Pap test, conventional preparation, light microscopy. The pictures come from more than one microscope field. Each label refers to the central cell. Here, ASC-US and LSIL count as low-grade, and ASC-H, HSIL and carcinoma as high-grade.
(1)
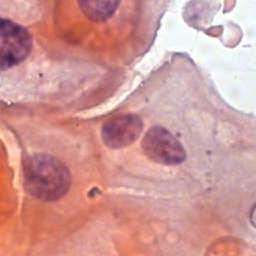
Classified as low-grade range, ASC-US to LSIL.
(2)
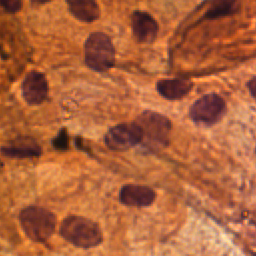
Negative (NILM).
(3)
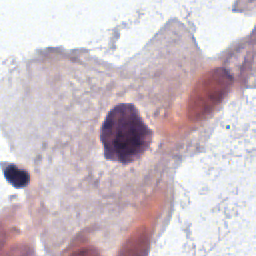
Seen here: low-grade range, ASC-US to LSIL.
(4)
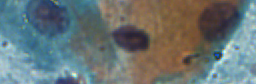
Interpretation: negative (NILM).
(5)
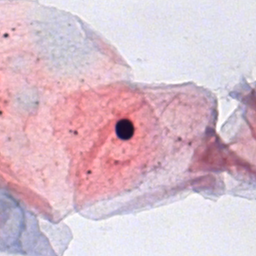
Negative (NILM).